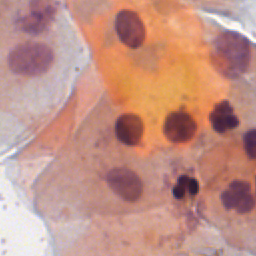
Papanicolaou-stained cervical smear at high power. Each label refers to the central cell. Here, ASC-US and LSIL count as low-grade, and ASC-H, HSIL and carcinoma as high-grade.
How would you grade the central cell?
Classified as negative for intraepithelial lesion or malignancy (NILM).